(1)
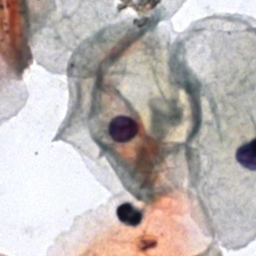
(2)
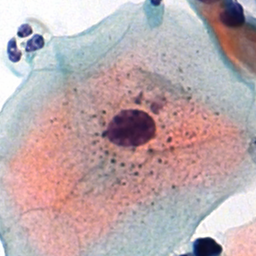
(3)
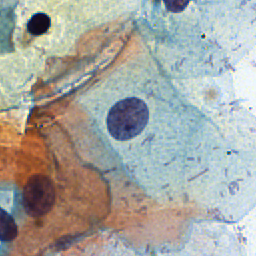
Papanicolaou-stained cervical smear at high power.
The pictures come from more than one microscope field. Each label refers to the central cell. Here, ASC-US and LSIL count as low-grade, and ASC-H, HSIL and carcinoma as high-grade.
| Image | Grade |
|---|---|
| 1 | negative for intraepithelial lesion or malignancy (NILM) |
| 2 | negative for intraepithelial lesion or malignancy (NILM) |
| 3 | negative for intraepithelial lesion or malignancy (NILM) |